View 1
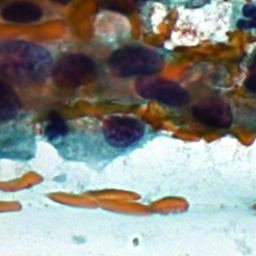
Pap test, conventional preparation, light microscopy.
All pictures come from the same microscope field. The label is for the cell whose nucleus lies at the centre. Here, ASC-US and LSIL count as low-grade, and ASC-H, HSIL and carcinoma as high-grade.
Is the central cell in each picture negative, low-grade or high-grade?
High-grade.
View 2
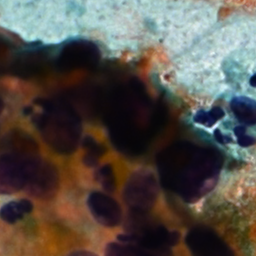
Interpretation: high-grade.
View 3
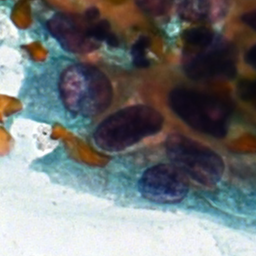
Interpretation: high-grade.
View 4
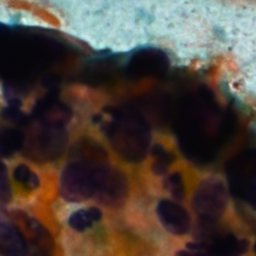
High-grade.
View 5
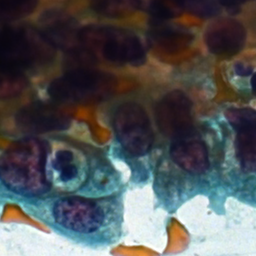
Classified as high-grade.
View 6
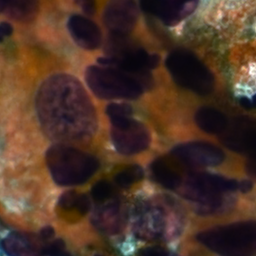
Classified as high-grade.
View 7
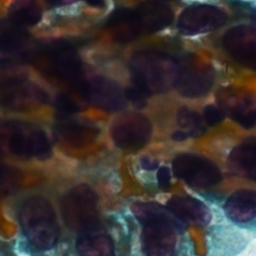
Interpretation: high-grade.
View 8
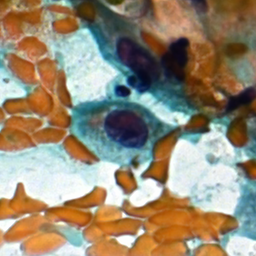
High-grade.